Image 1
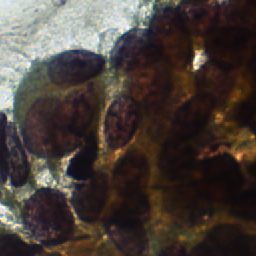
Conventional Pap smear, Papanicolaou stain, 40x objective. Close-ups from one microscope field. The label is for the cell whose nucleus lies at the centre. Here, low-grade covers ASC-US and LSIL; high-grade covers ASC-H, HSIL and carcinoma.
Grade: high-grade squamous abnormality (ASC-H, HSIL or carcinoma)
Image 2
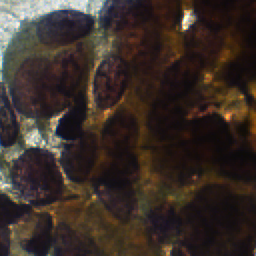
Grade: high-grade squamous abnormality (ASC-H, HSIL or carcinoma)